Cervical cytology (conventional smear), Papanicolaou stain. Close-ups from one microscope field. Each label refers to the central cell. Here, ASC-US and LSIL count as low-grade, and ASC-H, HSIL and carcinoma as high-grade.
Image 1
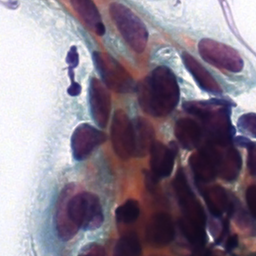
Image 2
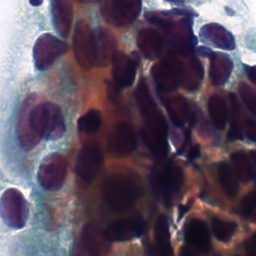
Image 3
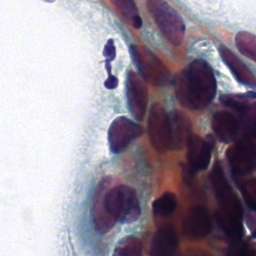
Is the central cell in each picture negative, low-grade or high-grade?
Image 1: high-grade range, ASC-H to squamous cell carcinoma
Image 2: high-grade range, ASC-H to squamous cell carcinoma
Image 3: high-grade range, ASC-H to squamous cell carcinoma